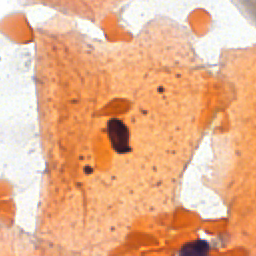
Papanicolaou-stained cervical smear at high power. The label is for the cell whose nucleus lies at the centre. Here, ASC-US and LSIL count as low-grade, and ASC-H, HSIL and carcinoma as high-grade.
Grade: negative (NILM)